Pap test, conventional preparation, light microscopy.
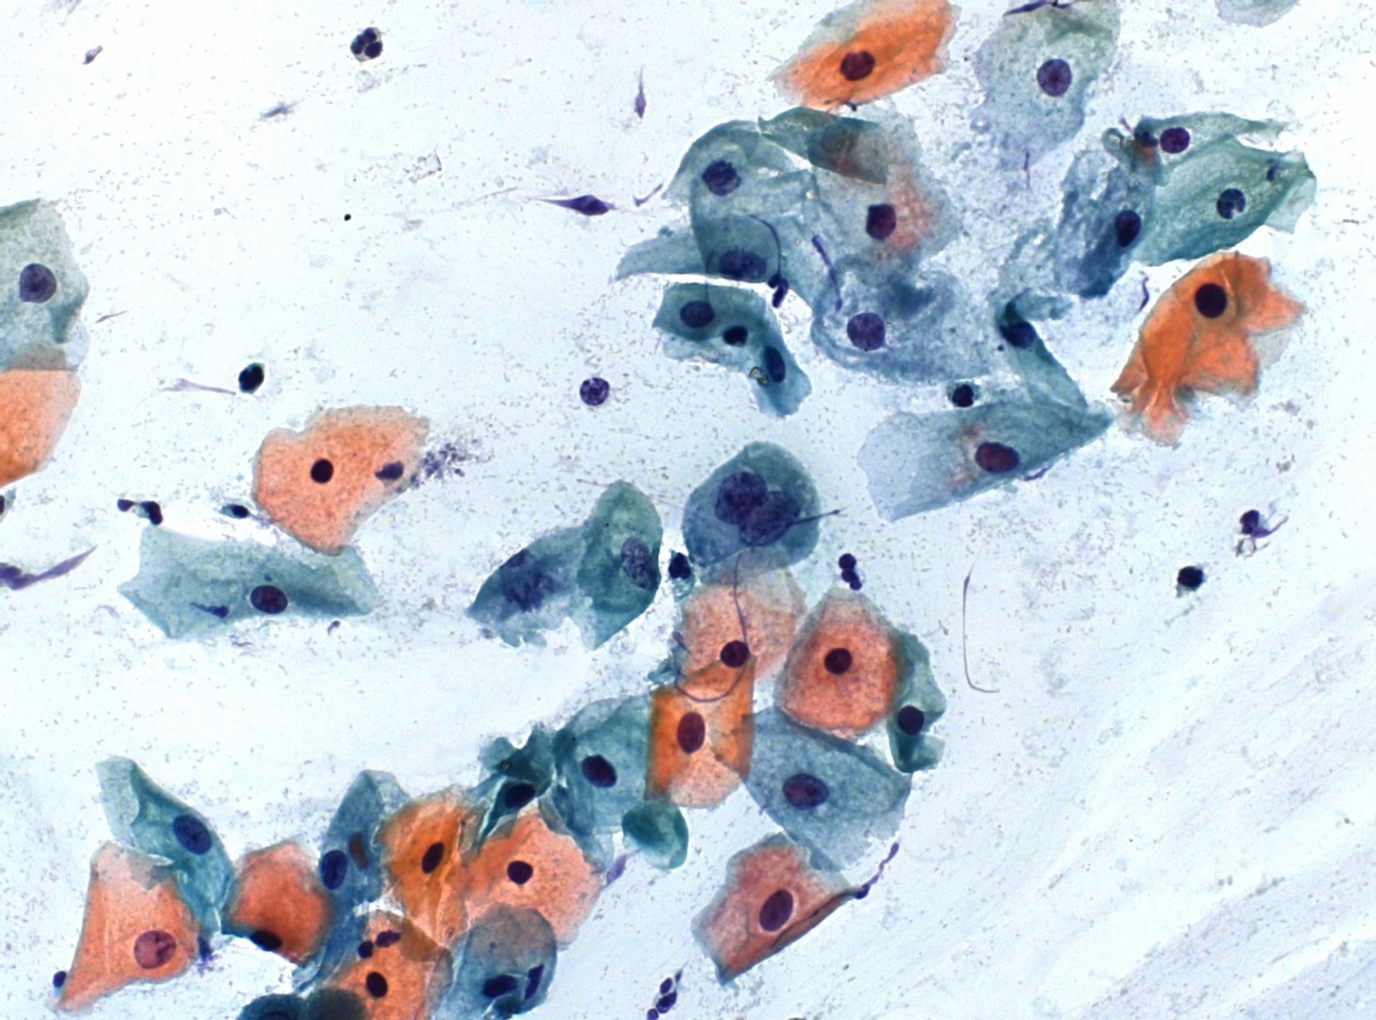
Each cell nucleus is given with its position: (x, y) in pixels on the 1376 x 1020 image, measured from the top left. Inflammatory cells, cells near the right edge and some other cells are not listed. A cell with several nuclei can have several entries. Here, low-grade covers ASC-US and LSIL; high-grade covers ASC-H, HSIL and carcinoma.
Low-grade: (741, 494); (768, 516); (641, 562)
Negative for intraepithelial lesion or malignancy (NILM): (858, 66); (1058, 84); (1178, 144); (727, 175); (1235, 206); (886, 222); (1134, 222); (752, 262); (37, 282); (1211, 296); (702, 312); (1018, 326); (875, 328); (776, 368); (1006, 459); (319, 475); (270, 599); (842, 654); (738, 655); (918, 710); (695, 730); (598, 766); (516, 790); (810, 792); (195, 839); (438, 851); (338, 868); (527, 868); (780, 906); (270, 938); (158, 948); (376, 983); (499, 983)
Listed nuclei by grade: 33 NILM and 3 low-grade.
Highest grade among these cells: low-grade range, ASC-US to LSIL.